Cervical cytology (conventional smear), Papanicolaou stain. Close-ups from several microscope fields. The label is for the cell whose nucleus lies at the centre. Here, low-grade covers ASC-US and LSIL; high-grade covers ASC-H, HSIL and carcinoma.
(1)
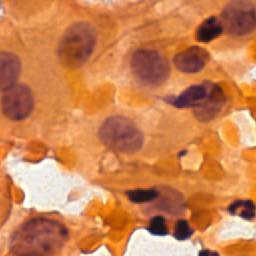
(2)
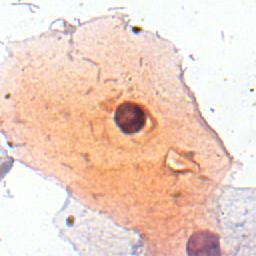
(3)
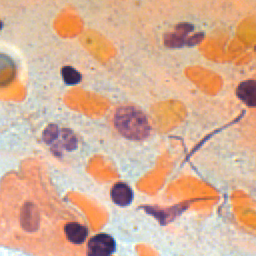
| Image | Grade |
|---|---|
| 1 | negative (NILM) |
| 2 | negative (NILM) |
| 3 | negative (NILM) |